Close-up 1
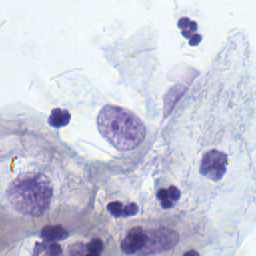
Conventional Pap smear, Papanicolaou stain, 40x objective.
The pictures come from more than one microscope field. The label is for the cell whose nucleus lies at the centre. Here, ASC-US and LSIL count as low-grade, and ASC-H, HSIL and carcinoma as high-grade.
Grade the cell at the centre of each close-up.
Interpretation: low-grade range, ASC-US to LSIL.
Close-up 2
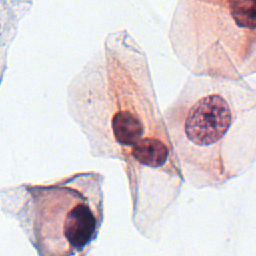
Low-grade range, ASC-US to LSIL.
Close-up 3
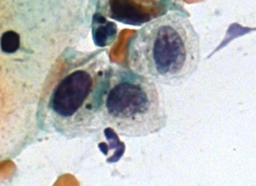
Classified as high-grade.
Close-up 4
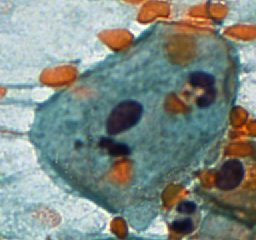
Read as negative (NILM).
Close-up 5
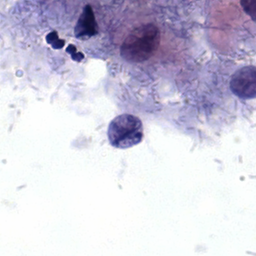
Read as negative (NILM).